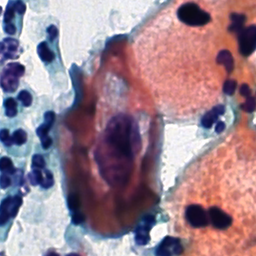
Papanicolaou-stained cervical smear at high power.
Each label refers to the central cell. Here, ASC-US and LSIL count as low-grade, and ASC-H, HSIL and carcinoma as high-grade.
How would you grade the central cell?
Seen here: atypical or low-grade squamous change (ASC-US or LSIL).